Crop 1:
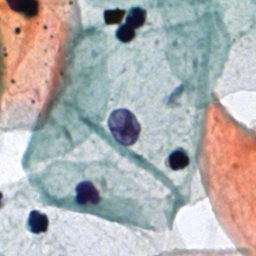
Cervical cytology (conventional smear), Papanicolaou stain.
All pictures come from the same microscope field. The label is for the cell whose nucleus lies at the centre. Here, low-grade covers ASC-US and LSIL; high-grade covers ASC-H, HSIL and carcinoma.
{"grade": "NILM"}
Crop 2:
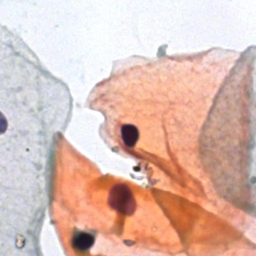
{"grade": "NILM"}
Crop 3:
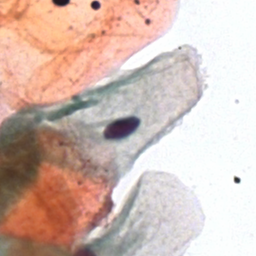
{"grade": "NILM"}
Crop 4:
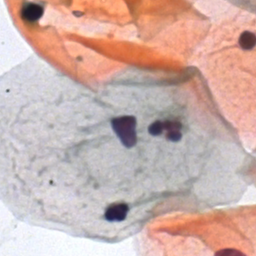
{"grade": "NILM"}